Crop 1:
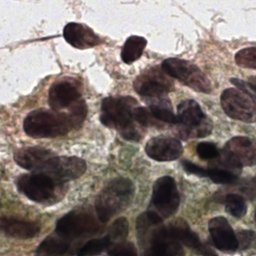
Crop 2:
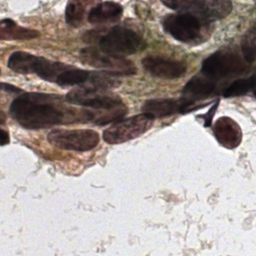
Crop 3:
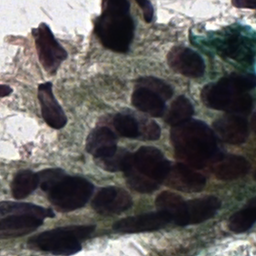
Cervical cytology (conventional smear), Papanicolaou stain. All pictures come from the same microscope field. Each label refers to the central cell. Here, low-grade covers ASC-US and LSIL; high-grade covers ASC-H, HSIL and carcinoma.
Crop 1: high-grade squamous abnormality (ASC-H, HSIL or carcinoma)
Crop 2: high-grade squamous abnormality (ASC-H, HSIL or carcinoma)
Crop 3: high-grade squamous abnormality (ASC-H, HSIL or carcinoma)